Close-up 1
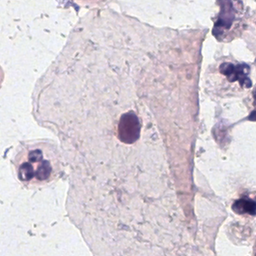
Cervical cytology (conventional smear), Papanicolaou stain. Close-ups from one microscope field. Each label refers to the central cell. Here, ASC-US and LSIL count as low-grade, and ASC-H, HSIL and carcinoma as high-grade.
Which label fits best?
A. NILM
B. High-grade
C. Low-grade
A. NILM
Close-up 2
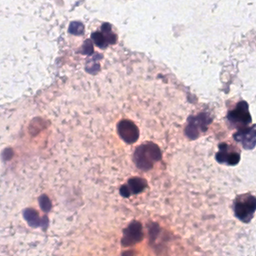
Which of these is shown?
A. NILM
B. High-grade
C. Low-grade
A. NILM
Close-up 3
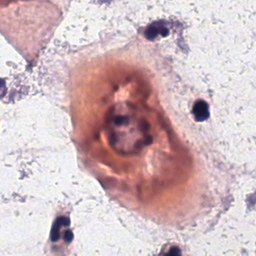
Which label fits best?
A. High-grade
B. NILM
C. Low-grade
C. Low-grade